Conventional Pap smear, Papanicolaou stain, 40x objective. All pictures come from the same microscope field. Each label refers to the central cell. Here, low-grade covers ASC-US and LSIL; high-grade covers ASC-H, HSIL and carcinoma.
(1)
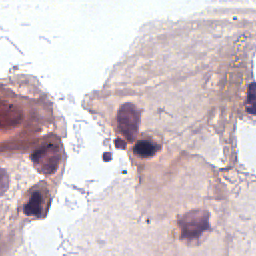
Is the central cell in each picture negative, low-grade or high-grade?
Read as NILM.
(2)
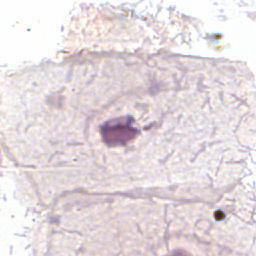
Read as NILM.
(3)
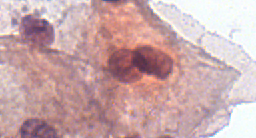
Interpretation: NILM.
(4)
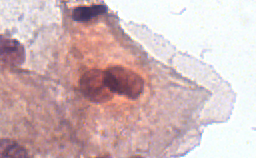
Seen here: NILM.